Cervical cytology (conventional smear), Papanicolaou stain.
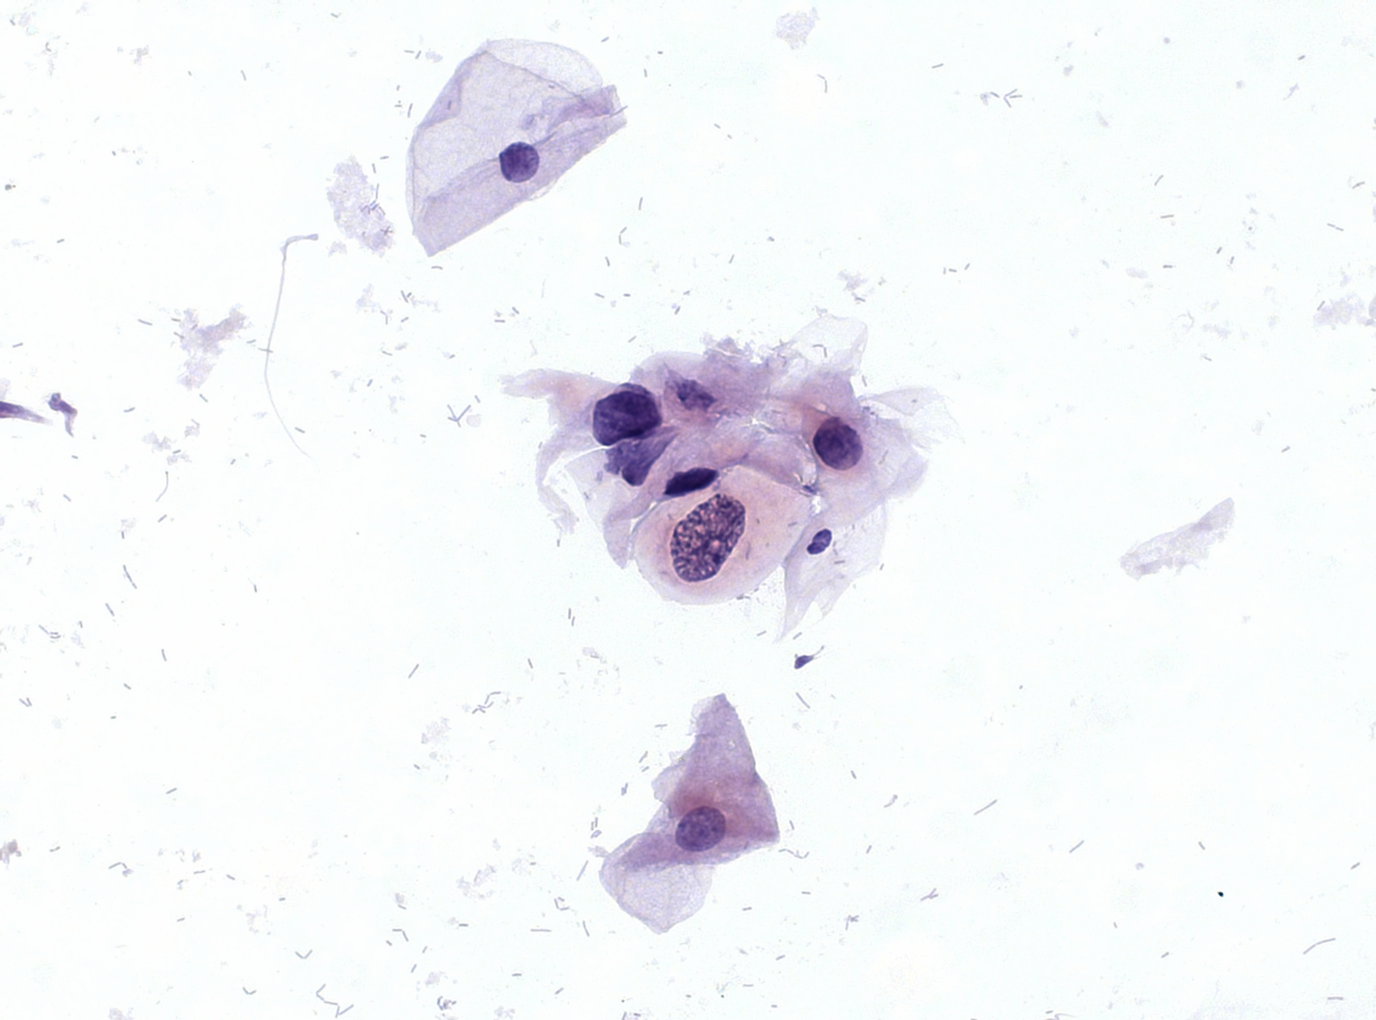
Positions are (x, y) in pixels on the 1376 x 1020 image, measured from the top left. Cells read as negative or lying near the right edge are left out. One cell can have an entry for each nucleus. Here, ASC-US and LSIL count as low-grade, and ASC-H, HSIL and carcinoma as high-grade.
- (625, 416): low-grade (ASC-US or LSIL)
- (838, 443): low-grade (ASC-US or LSIL)
- (692, 480): low-grade (ASC-US or LSIL)
- (710, 538): low-grade (ASC-US or LSIL)
Highest grade among these cells: low-grade range, ASC-US to LSIL.